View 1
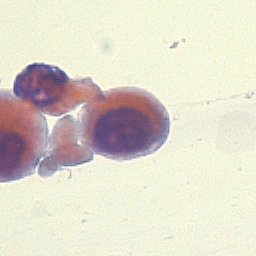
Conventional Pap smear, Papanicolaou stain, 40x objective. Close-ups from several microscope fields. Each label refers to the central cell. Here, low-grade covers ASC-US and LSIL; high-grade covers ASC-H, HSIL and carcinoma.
Interpretation: high-grade (ASC-H or worse).
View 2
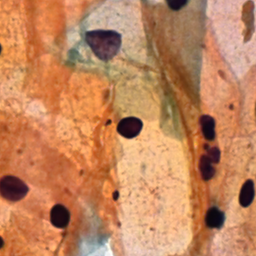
Negative (NILM).
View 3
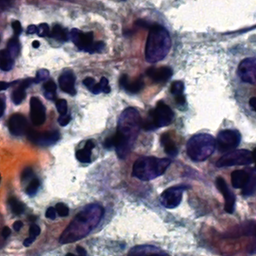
High-grade (ASC-H or worse).
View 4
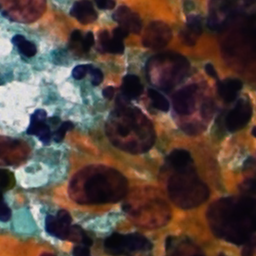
Classified as high-grade (ASC-H or worse).
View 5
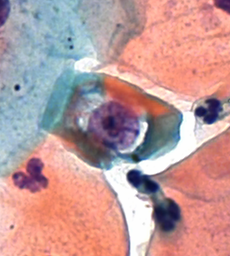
Read as atypical or low-grade squamous change (ASC-US or LSIL).
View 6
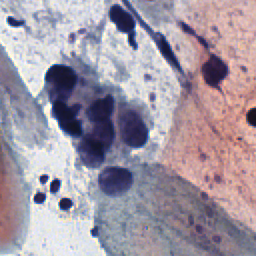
Read as negative (NILM).
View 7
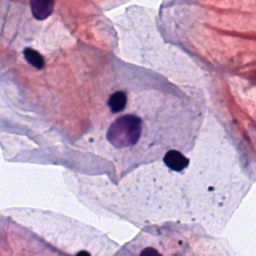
Negative (NILM).
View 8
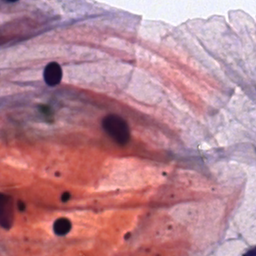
Read as negative (NILM).